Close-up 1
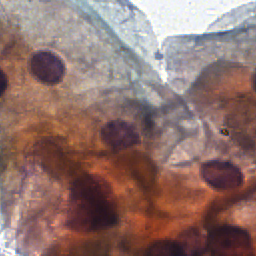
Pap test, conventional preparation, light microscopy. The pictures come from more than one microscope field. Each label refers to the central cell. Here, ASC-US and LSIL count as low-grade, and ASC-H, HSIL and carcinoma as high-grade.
Seen here: negative (NILM).
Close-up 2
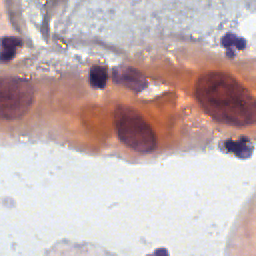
Classified as low-grade.
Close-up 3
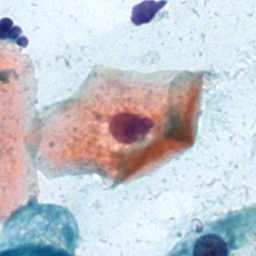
Seen here: negative (NILM).
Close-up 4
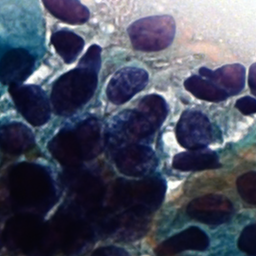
Seen here: high-grade (ASC-H or worse).
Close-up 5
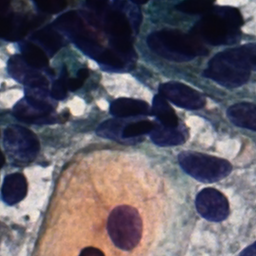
Classified as high-grade (ASC-H or worse).
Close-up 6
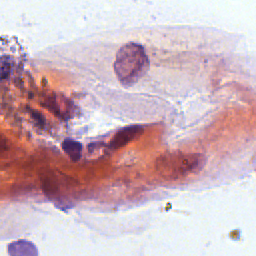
Seen here: low-grade.